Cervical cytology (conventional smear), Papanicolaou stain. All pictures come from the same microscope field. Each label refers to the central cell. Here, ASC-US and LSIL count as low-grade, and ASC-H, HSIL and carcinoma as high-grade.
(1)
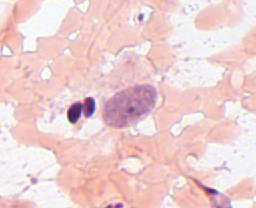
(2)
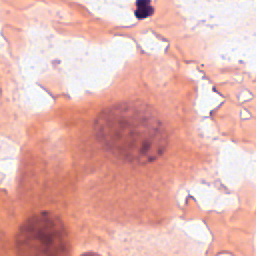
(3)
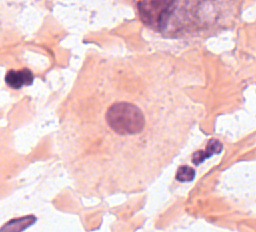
Image 1: NILM
Image 2: low-grade (ASC-US or LSIL)
Image 3: NILM